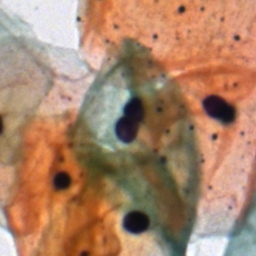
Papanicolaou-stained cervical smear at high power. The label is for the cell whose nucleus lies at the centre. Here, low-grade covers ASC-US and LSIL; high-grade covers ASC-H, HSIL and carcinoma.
NILM.